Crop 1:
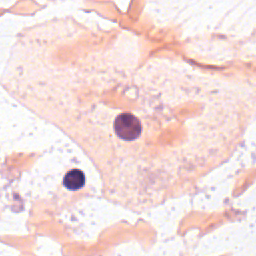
Cervical cytology (conventional smear), Papanicolaou stain.
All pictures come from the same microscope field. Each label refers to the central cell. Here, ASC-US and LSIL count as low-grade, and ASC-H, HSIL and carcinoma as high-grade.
Negative for intraepithelial lesion or malignancy (NILM).
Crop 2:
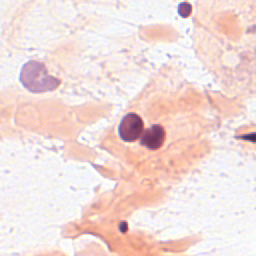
Classified as negative for intraepithelial lesion or malignancy (NILM).
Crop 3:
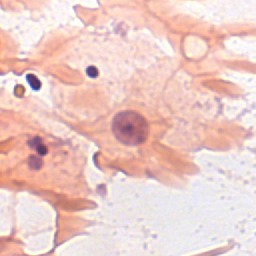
Negative for intraepithelial lesion or malignancy (NILM).
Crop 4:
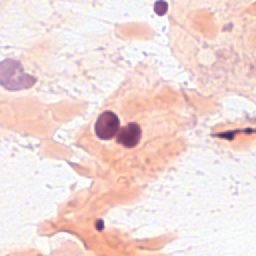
Classified as negative for intraepithelial lesion or malignancy (NILM).